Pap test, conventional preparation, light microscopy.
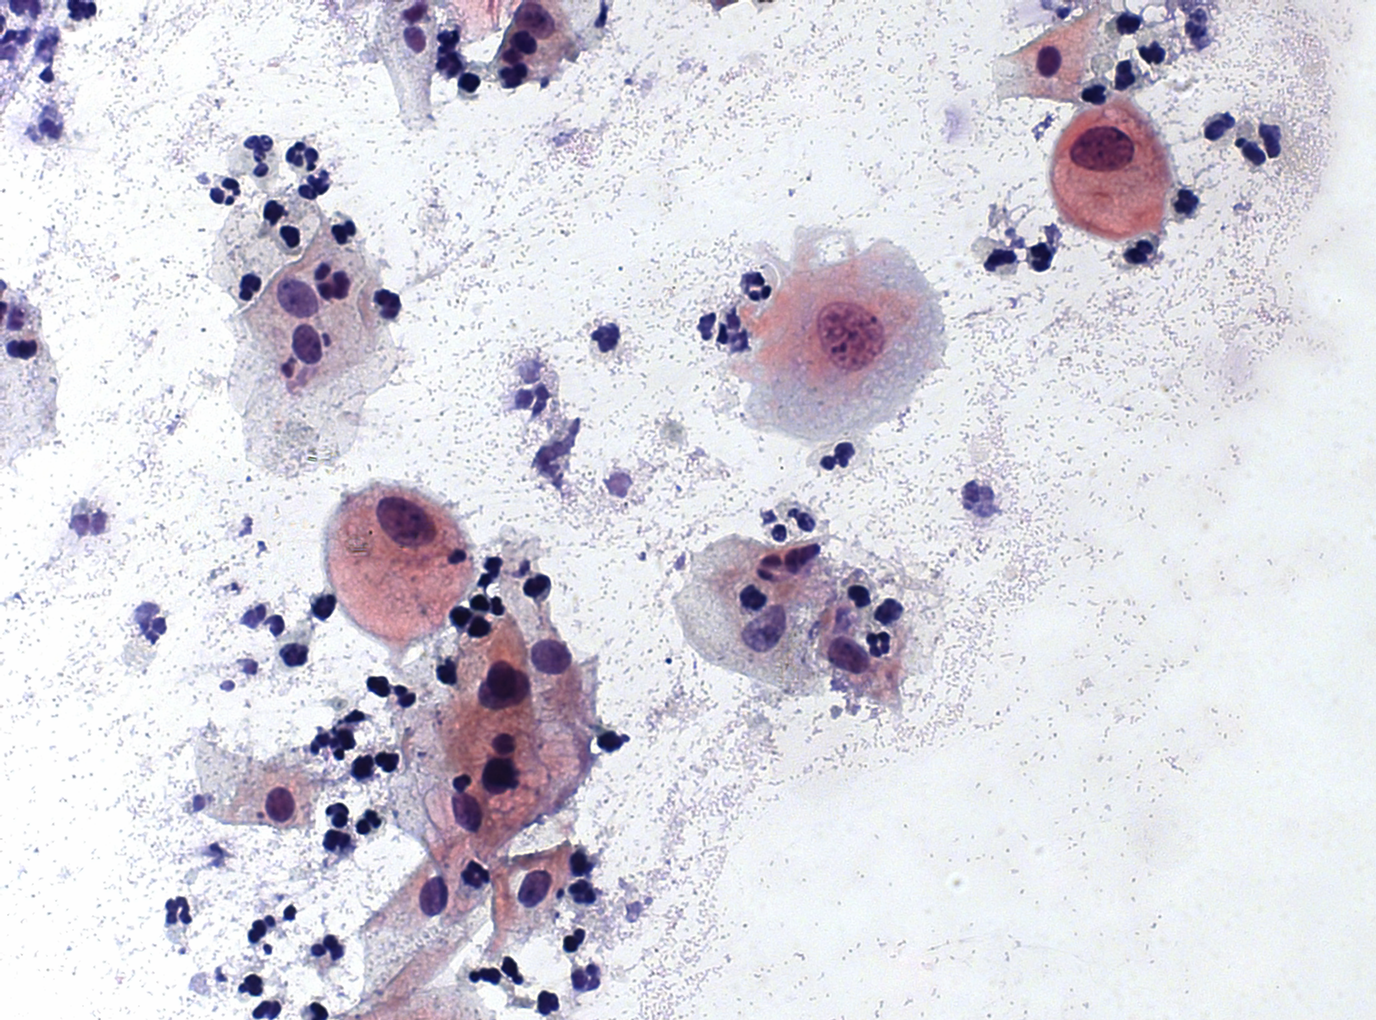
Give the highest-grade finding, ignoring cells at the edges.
Atypical or low-grade squamous change (ASC-US or LSIL).
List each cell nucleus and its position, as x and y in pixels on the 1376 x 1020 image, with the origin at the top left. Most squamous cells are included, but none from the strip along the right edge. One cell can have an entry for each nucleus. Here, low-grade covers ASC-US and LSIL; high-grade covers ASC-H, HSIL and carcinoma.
Low-grade range, ASC-US to LSIL: x=1104, y=147; x=850, y=332; x=404, y=521
NILM: x=534, y=18; x=412, y=38; x=1048, y=56; x=294, y=295; x=310, y=343; x=764, y=625; x=843, y=652; x=550, y=653; x=498, y=670; x=499, y=773; x=282, y=803; x=470, y=811; x=534, y=881; x=435, y=890